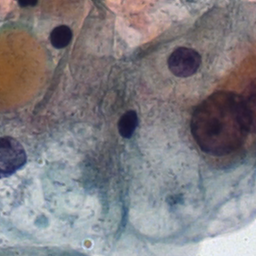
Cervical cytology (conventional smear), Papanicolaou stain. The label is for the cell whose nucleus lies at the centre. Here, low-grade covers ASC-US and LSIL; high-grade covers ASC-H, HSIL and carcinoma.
Grade: negative (NILM)